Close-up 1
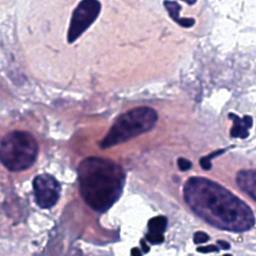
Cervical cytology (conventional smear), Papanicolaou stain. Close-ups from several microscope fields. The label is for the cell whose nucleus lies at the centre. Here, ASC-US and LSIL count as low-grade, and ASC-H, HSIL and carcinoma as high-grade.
Read as atypical or low-grade squamous change (ASC-US or LSIL).
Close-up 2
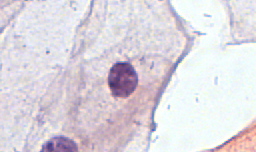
Read as NILM.
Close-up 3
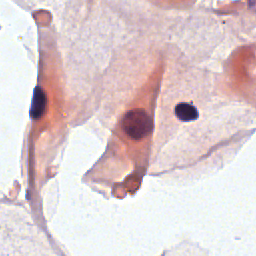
Seen here: NILM.
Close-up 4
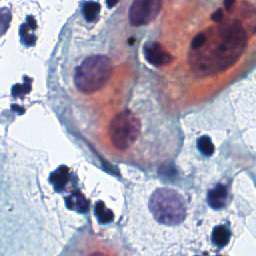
NILM.
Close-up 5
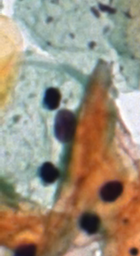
Classified as NILM.
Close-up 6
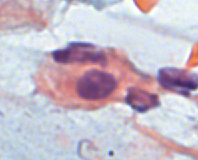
Classified as NILM.